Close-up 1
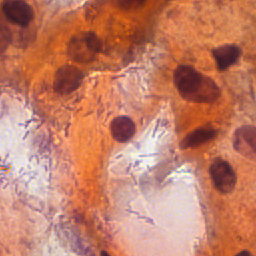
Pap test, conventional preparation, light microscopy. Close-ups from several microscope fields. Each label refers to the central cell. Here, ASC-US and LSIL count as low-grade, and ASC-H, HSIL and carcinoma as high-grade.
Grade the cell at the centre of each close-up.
Read as NILM.
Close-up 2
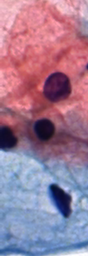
Seen here: NILM.
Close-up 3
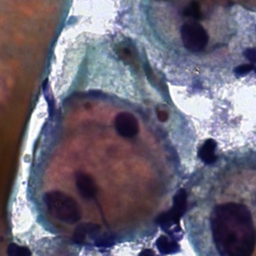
NILM.
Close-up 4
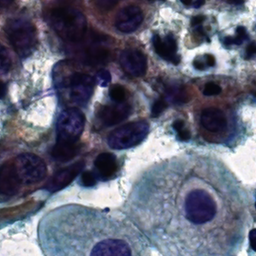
High-grade squamous abnormality (ASC-H, HSIL or carcinoma).